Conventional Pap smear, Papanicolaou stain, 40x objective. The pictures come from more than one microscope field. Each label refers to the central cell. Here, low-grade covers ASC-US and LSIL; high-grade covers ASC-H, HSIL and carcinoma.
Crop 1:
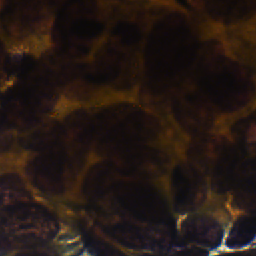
Grade: high-grade
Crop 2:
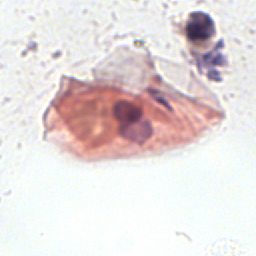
Grade: NILM
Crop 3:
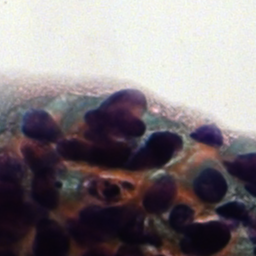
Grade: high-grade
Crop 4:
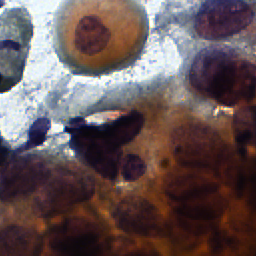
Grade: high-grade
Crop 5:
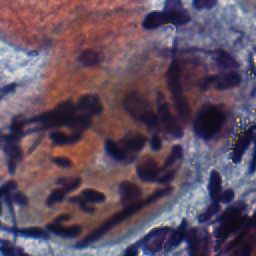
Grade: NILM